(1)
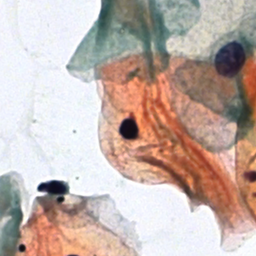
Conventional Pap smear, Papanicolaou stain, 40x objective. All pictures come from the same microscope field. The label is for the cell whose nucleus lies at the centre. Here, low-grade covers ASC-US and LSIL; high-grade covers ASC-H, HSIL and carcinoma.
{"grade": "NILM"}
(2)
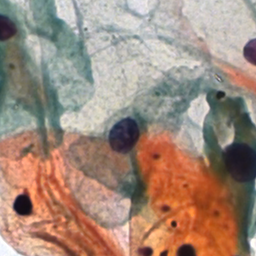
{"grade": "NILM"}
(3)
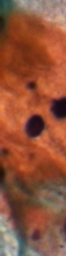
{"grade": "NILM"}